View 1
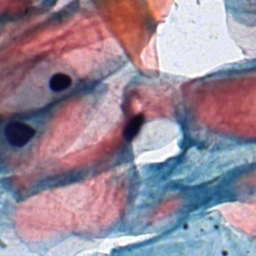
Conventional Pap smear, Papanicolaou stain, 40x objective.
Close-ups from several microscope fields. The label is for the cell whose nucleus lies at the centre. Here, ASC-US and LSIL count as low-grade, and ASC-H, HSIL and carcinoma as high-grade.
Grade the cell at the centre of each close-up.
NILM.
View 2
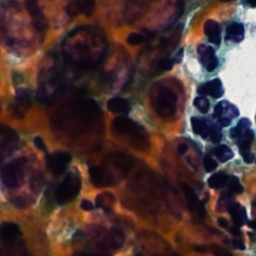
High-grade (ASC-H or worse).